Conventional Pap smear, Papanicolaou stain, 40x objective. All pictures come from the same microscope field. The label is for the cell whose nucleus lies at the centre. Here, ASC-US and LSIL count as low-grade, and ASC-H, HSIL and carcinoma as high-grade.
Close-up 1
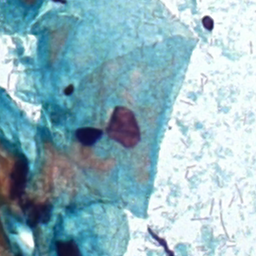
Classified as negative for intraepithelial lesion or malignancy (NILM).
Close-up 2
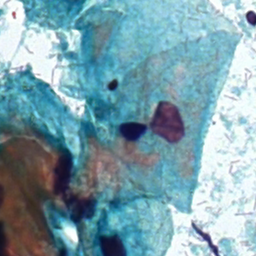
Negative for intraepithelial lesion or malignancy (NILM).